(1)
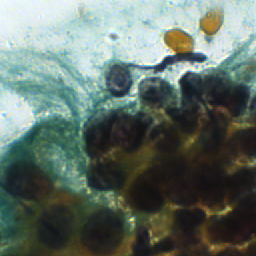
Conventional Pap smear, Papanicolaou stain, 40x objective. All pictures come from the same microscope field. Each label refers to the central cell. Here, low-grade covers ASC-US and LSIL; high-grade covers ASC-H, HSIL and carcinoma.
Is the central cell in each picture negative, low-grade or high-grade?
High-grade squamous abnormality (ASC-H, HSIL or carcinoma).
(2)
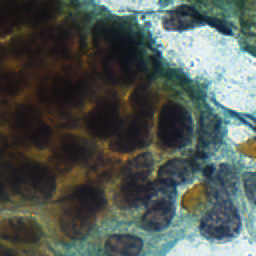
Interpretation: high-grade squamous abnormality (ASC-H, HSIL or carcinoma).
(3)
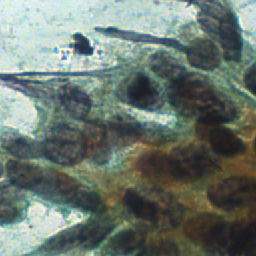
Seen here: high-grade squamous abnormality (ASC-H, HSIL or carcinoma).
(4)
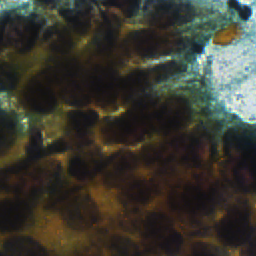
High-grade squamous abnormality (ASC-H, HSIL or carcinoma).